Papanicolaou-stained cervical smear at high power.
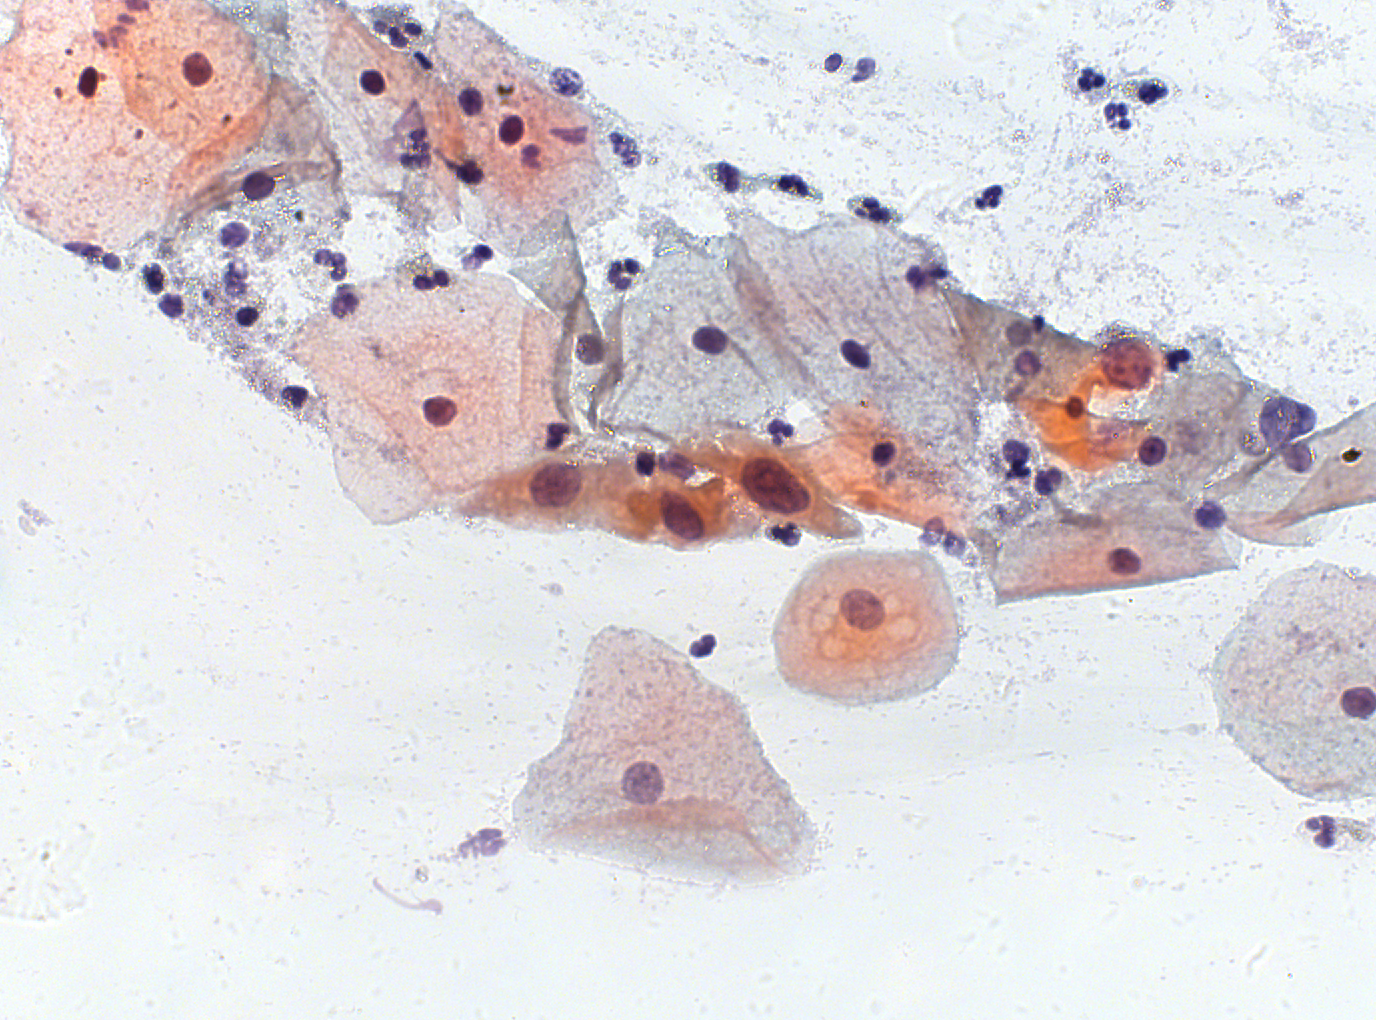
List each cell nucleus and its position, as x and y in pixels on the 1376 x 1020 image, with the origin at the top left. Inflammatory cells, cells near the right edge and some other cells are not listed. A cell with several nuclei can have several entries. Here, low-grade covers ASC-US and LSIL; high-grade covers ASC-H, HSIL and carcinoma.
NILM at x=199, y=67
NILM at x=84, y=78
NILM at x=369, y=83
NILM at x=474, y=95
NILM at x=514, y=124
NILM at x=260, y=184
NILM at x=722, y=343
NILM at x=594, y=349
NILM at x=849, y=350
Low-grade at x=1133, y=358
NILM at x=1023, y=366
NILM at x=448, y=408
NILM at x=885, y=442
NILM at x=1012, y=451
NILM at x=1153, y=453
Low-grade at x=779, y=482
Low-grade at x=559, y=484
Low-grade at x=675, y=515
NILM at x=1212, y=515
NILM at x=1118, y=573
NILM at x=865, y=613
NILM at x=648, y=780
Listed nuclei by grade: 18 NILM and 4 low-grade.
Most severe finding listed: low-grade range, ASC-US to LSIL.